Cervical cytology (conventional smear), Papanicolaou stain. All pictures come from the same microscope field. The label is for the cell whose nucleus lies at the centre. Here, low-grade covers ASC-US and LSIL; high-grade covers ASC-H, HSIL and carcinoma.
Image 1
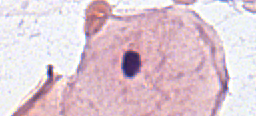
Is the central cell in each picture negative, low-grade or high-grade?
NILM.
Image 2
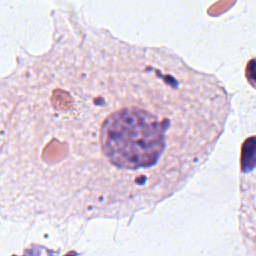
Read as low-grade.
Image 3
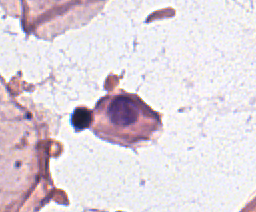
Classified as NILM.
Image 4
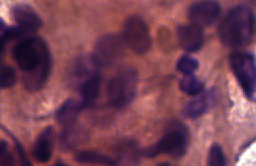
Low-grade.
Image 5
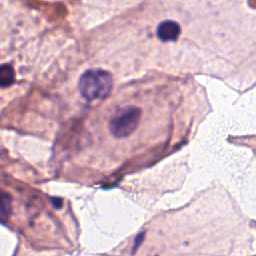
NILM.
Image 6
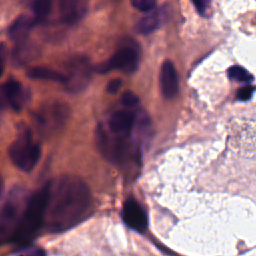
Classified as low-grade.
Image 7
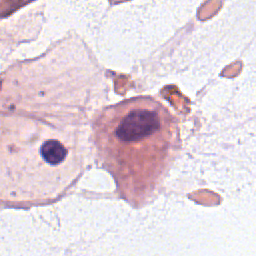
Seen here: NILM.
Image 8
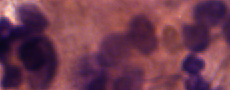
Classified as low-grade.